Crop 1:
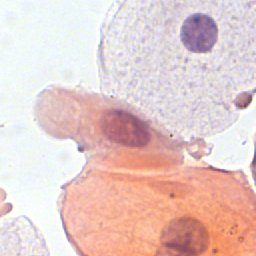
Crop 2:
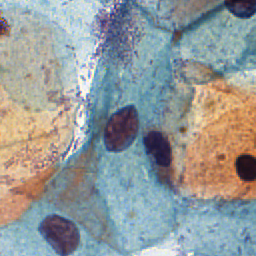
Papanicolaou-stained cervical smear at high power.
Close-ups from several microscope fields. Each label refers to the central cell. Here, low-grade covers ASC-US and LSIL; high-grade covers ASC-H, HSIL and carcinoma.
Crop 1: NILM
Crop 2: NILM